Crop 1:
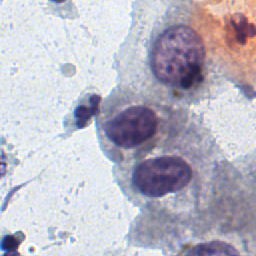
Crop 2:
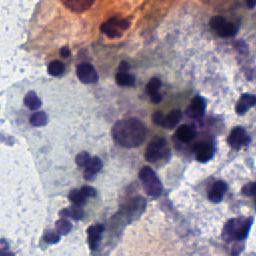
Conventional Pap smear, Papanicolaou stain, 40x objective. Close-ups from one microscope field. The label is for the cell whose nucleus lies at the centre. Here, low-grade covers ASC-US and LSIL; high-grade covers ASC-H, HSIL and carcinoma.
Crop 1: low-grade
Crop 2: negative for intraepithelial lesion or malignancy (NILM)